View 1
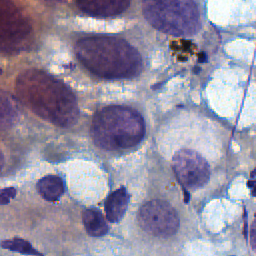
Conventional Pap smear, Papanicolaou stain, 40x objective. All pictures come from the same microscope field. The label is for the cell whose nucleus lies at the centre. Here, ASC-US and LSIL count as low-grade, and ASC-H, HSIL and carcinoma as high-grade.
High-grade range, ASC-H to squamous cell carcinoma.
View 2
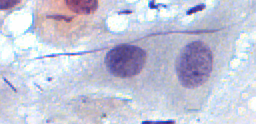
NILM.
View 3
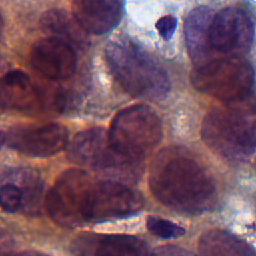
Read as high-grade range, ASC-H to squamous cell carcinoma.
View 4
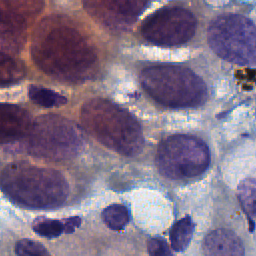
Seen here: high-grade range, ASC-H to squamous cell carcinoma.
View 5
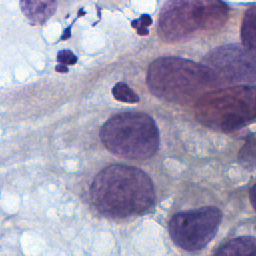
Classified as high-grade range, ASC-H to squamous cell carcinoma.